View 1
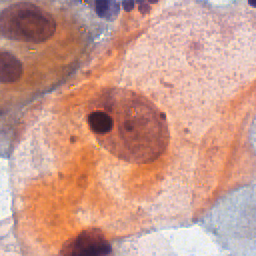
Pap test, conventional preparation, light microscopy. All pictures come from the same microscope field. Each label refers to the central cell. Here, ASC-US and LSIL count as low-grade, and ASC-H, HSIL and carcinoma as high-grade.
Low-grade (ASC-US or LSIL).
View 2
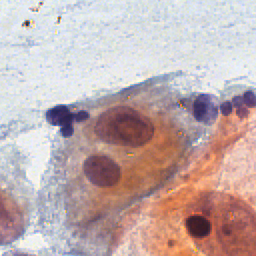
Classified as low-grade (ASC-US or LSIL).
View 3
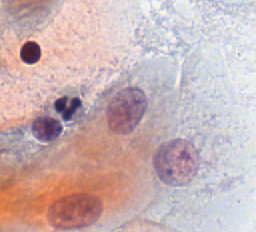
Negative (NILM).